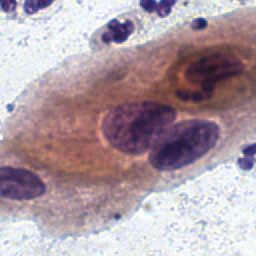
Cervical cytology (conventional smear), Papanicolaou stain.
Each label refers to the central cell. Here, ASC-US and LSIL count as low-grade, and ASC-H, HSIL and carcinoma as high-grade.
Classified as atypical or low-grade squamous change (ASC-US or LSIL).